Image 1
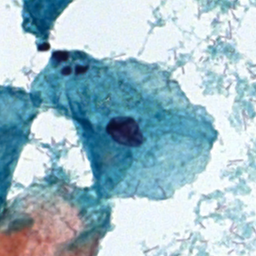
Conventional Pap smear, Papanicolaou stain, 40x objective.
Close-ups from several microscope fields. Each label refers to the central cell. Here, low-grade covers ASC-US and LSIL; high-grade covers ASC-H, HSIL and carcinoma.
NILM.
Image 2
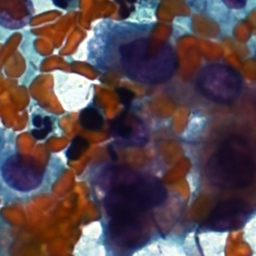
High-grade (ASC-H or worse).
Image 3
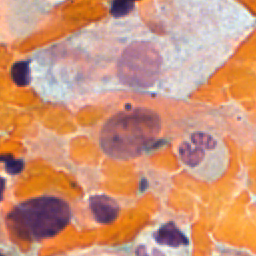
Interpretation: NILM.
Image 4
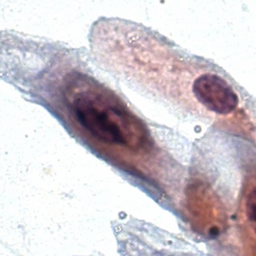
Interpretation: atypical or low-grade squamous change (ASC-US or LSIL).
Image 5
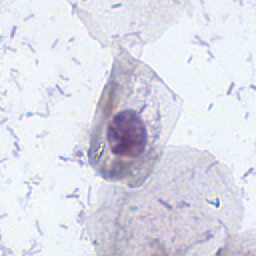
Interpretation: atypical or low-grade squamous change (ASC-US or LSIL).
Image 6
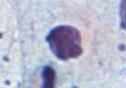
Seen here: NILM.